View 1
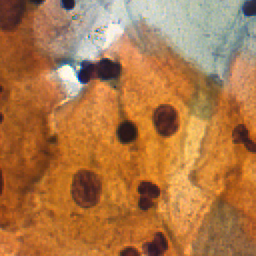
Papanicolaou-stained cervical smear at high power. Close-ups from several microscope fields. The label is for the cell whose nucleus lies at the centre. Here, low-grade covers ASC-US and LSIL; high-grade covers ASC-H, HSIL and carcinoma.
Negative (NILM).
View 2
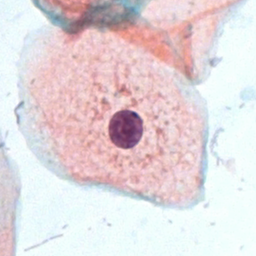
Interpretation: negative (NILM).
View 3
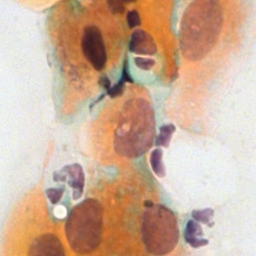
High-grade (ASC-H or worse).
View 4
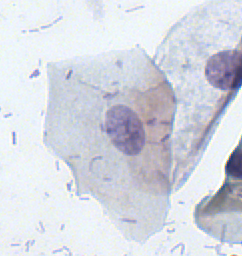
Classified as negative (NILM).
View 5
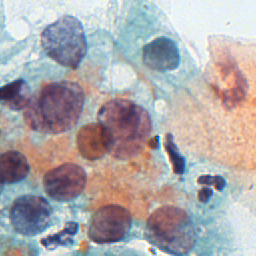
Interpretation: high-grade (ASC-H or worse).
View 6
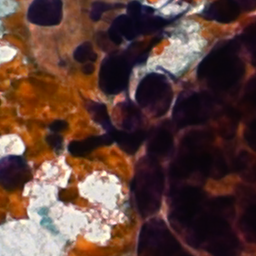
Seen here: high-grade (ASC-H or worse).